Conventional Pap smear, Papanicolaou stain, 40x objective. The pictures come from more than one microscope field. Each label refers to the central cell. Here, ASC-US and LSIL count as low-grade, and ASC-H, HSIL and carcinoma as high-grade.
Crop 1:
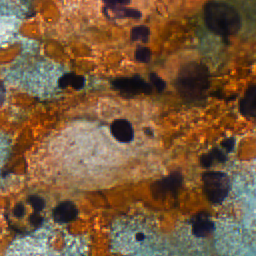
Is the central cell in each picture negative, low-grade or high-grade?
Classified as NILM.
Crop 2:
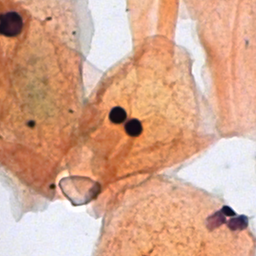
Seen here: NILM.
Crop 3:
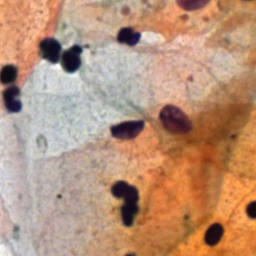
Seen here: NILM.
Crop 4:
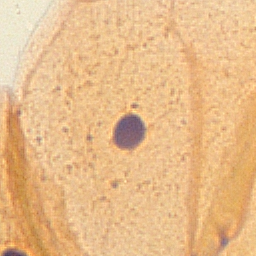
Classified as NILM.
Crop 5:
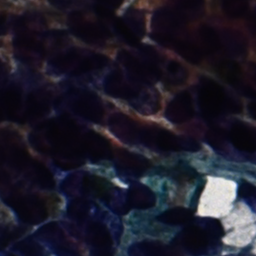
Read as high-grade.